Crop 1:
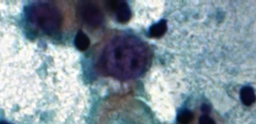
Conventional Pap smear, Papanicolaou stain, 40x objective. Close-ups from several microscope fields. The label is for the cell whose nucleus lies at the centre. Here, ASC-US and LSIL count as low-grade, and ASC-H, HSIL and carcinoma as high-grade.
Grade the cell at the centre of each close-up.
Read as high-grade range, ASC-H to squamous cell carcinoma.
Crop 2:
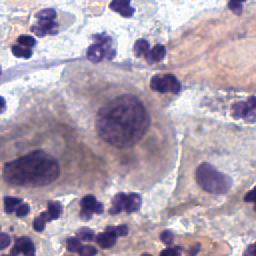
Interpretation: low-grade.
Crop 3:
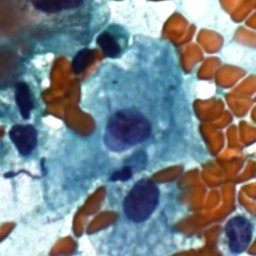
Classified as NILM.
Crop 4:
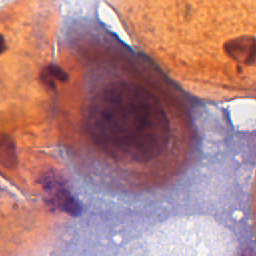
Classified as low-grade.
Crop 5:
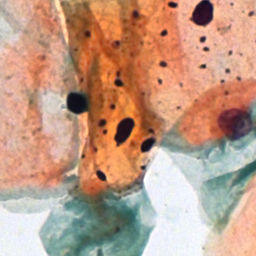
NILM.
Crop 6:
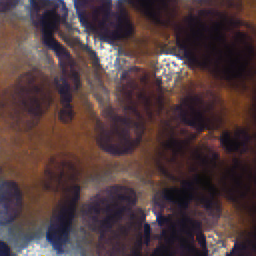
High-grade range, ASC-H to squamous cell carcinoma.
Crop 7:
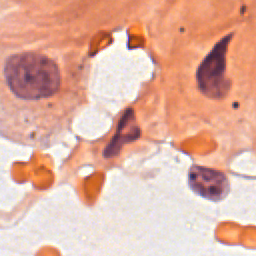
Classified as low-grade.
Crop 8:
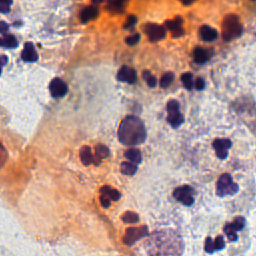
Interpretation: NILM.